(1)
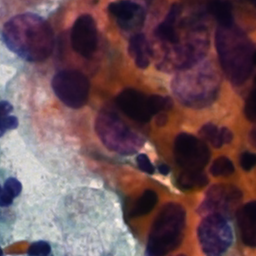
Pap test, conventional preparation, light microscopy.
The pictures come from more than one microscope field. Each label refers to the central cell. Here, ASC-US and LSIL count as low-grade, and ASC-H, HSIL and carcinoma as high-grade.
Grade: high-grade range, ASC-H to squamous cell carcinoma
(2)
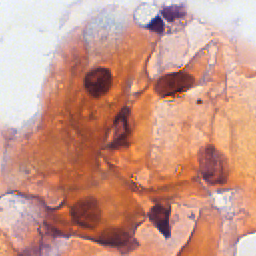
Grade: negative (NILM)